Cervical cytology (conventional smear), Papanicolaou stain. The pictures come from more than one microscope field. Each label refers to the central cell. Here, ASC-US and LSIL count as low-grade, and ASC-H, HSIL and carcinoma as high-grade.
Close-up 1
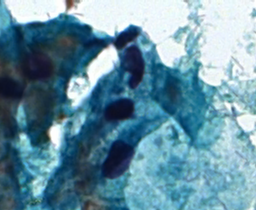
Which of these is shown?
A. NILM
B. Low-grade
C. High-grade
A. NILM
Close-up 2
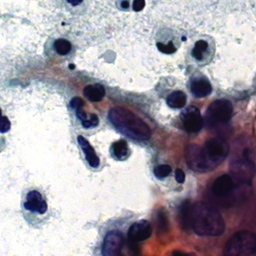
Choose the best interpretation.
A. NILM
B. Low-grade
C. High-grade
C. High-grade
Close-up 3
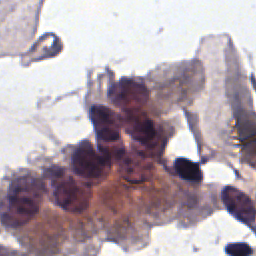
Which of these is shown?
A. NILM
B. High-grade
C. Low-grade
A. NILM